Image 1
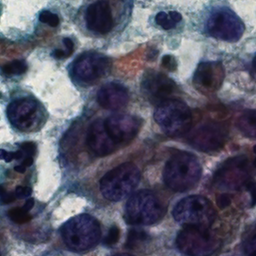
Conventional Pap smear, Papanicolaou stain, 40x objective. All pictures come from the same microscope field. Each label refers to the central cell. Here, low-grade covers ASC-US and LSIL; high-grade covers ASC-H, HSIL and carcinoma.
Read as high-grade range, ASC-H to squamous cell carcinoma.
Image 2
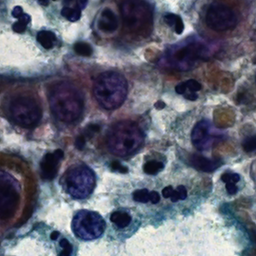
Seen here: high-grade range, ASC-H to squamous cell carcinoma.
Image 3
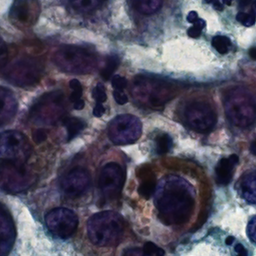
Seen here: high-grade range, ASC-H to squamous cell carcinoma.